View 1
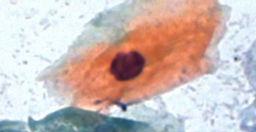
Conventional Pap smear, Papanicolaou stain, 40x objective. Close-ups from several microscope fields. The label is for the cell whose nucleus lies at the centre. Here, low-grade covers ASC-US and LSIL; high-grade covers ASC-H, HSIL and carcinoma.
Interpretation: negative for intraepithelial lesion or malignancy (NILM).
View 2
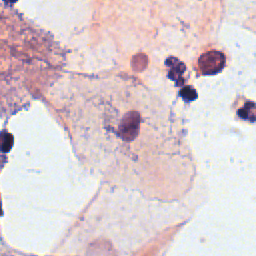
Seen here: negative for intraepithelial lesion or malignancy (NILM).
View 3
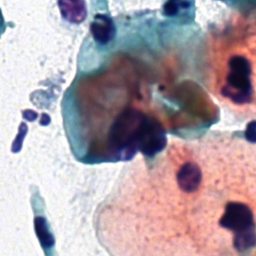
Classified as atypical or low-grade squamous change (ASC-US or LSIL).
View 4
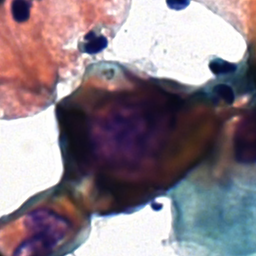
Interpretation: atypical or low-grade squamous change (ASC-US or LSIL).
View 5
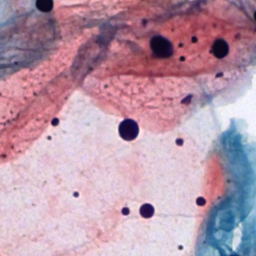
Classified as negative for intraepithelial lesion or malignancy (NILM).